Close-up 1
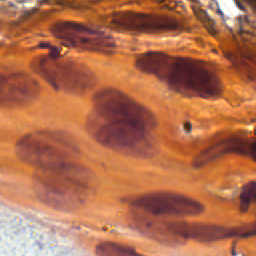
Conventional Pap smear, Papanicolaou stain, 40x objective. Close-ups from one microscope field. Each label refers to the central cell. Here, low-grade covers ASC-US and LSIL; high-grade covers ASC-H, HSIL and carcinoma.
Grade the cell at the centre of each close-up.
Seen here: low-grade range, ASC-US to LSIL.
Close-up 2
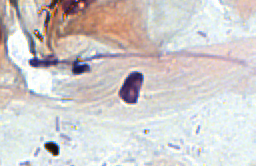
Interpretation: negative (NILM).